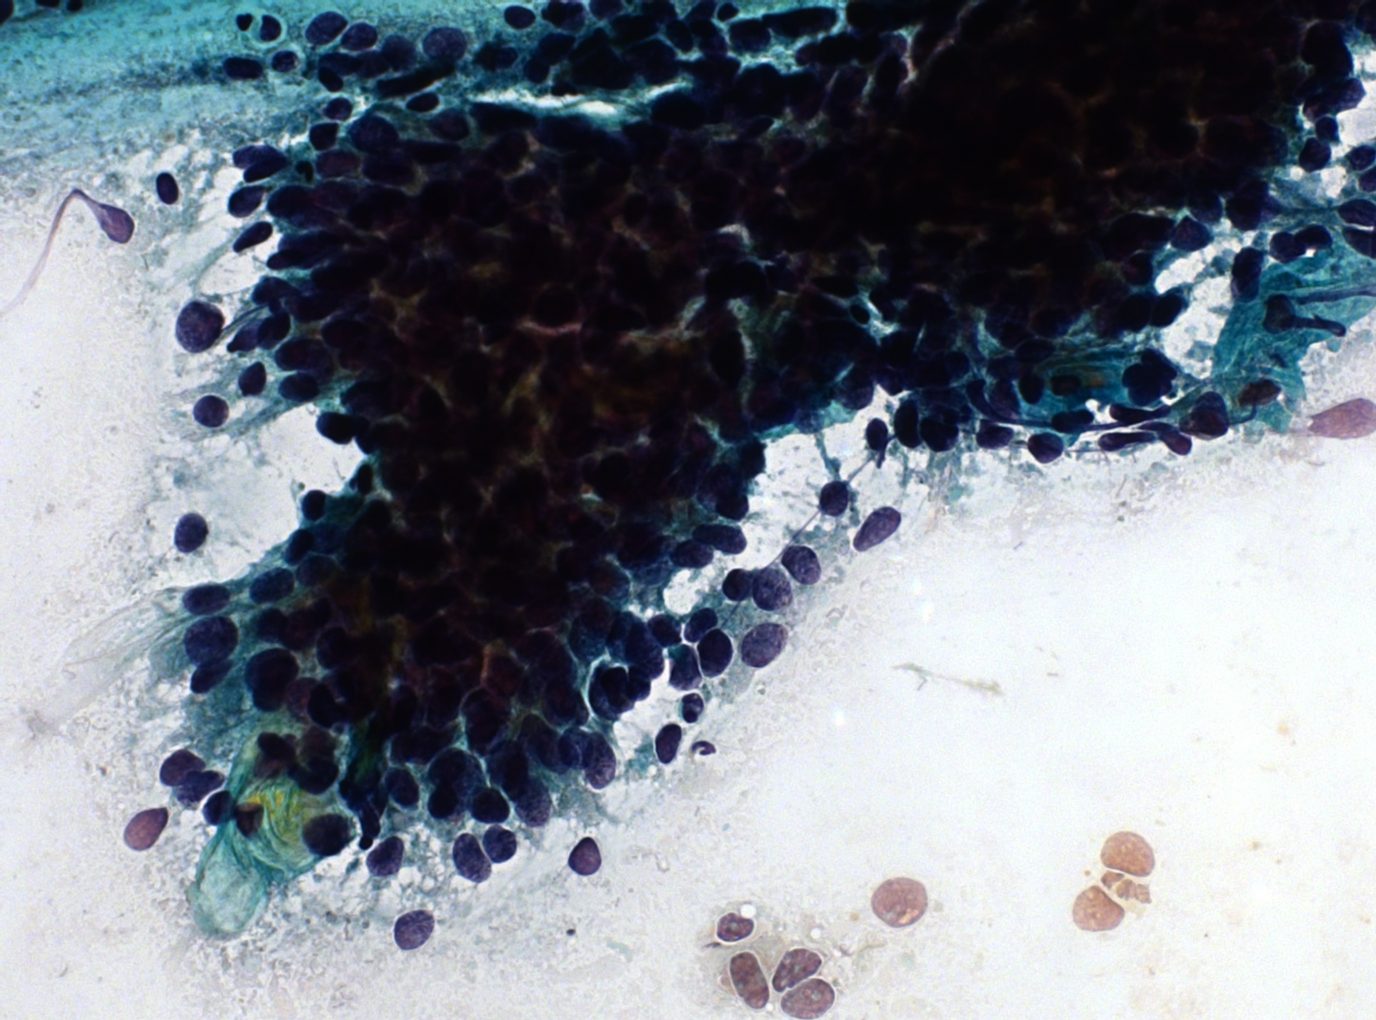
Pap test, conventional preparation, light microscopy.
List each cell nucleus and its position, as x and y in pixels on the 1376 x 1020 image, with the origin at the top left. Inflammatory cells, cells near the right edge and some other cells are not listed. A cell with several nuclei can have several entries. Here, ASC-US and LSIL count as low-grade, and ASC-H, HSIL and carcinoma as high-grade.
1. High-grade: x=521, y=14
2. High-grade: x=807, y=22
3. High-grade: x=404, y=53
4. High-grade: x=649, y=55
5. High-grade: x=333, y=60
6. High-grade: x=372, y=60
7. High-grade: x=239, y=66
8. High-grade: x=411, y=80
9. High-grade: x=813, y=85
10. High-grade: x=754, y=86
11. High-grade: x=850, y=89
12. High-grade: x=423, y=105
13. High-grade: x=684, y=109
14. High-grade: x=495, y=118
15. High-grade: x=320, y=134
16. High-grade: x=554, y=135
17. High-grade: x=644, y=136
18. High-grade: x=503, y=148
19. High-grade: x=429, y=151
20. High-grade: x=785, y=153
21. High-grade: x=266, y=161
22. High-grade: x=333, y=161
23. High-grade: x=254, y=200
24. High-grade: x=285, y=201
25. High-grade: x=251, y=230
26. High-grade: x=1188, y=237
27. High-grade: x=291, y=257
28. High-grade: x=1247, y=273
29. High-grade: x=1176, y=299
30. High-grade: x=201, y=318
31. High-grade: x=266, y=332
32. High-grade: x=302, y=347
33. High-grade: x=1154, y=354
34. High-grade: x=1143, y=375
35. High-grade: x=258, y=377
36. High-grade: x=309, y=383
37. High-grade: x=858, y=386
38. High-grade: x=1029, y=386
39. High-grade: x=1125, y=411
40. High-grade: x=215, y=414
41. High-grade: x=780, y=414
42. High-grade: x=1068, y=419
43. High-grade: x=333, y=423
44. High-grade: x=911, y=423
45. High-grade: x=1157, y=425
46. High-grade: x=989, y=429
47. High-grade: x=944, y=431
48. High-grade: x=882, y=432
49. High-grade: x=1173, y=437
50. High-grade: x=1112, y=438
51. High-grade: x=1052, y=441
52. High-grade: x=402, y=470
53. High-grade: x=836, y=497
54. High-grade: x=737, y=503
55. High-grade: x=378, y=510
56. High-grade: x=185, y=530
57. High-grade: x=723, y=531
58. High-grade: x=875, y=531
59. High-grade: x=309, y=535
60. High-grade: x=630, y=542
61. High-grade: x=690, y=560
62. High-grade: x=803, y=569
63. High-grade: x=605, y=572
64. High-grade: x=269, y=577
65. High-grade: x=746, y=579
66. High-grade: x=768, y=584
67. High-grade: x=203, y=592
68. High-grade: x=269, y=626
69. High-grade: x=701, y=626
70. High-grade: x=594, y=629
71. High-grade: x=666, y=629
72. High-grade: x=626, y=634
73. High-grade: x=213, y=643
74. High-grade: x=717, y=651
75. High-grade: x=777, y=651
76. High-grade: x=557, y=652
77. High-grade: x=507, y=668
78. High-grade: x=690, y=671
79. High-grade: x=276, y=676
80. High-grade: x=203, y=677
81. High-grade: x=605, y=695
82. High-grade: x=486, y=713
83. High-grade: x=666, y=742
84. High-grade: x=575, y=743
85. High-grade: x=314, y=746
86. High-grade: x=554, y=749
87. High-grade: x=597, y=757
88. High-grade: x=513, y=763
89. High-grade: x=182, y=767
90. High-grade: x=452, y=770
91. High-grade: x=408, y=781
92. High-grade: x=194, y=784
93. High-grade: x=449, y=796
94. High-grade: x=488, y=802
95. High-grade: x=225, y=805
96. High-grade: x=527, y=806
97. High-grade: x=248, y=812
98. High-grade: x=371, y=814
99. High-grade: x=159, y=820
100. High-grade: x=329, y=829
101. High-grade: x=384, y=848
102. High-grade: x=494, y=848
103. High-grade: x=467, y=853
104. High-grade: x=405, y=932
Listed nuclei by grade: 104 high-grade.
Highest grade among these cells: high-grade squamous abnormality (ASC-H, HSIL or carcinoma).